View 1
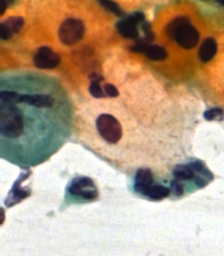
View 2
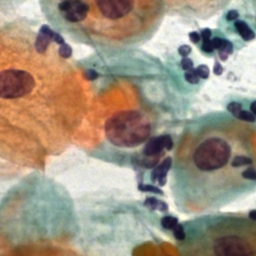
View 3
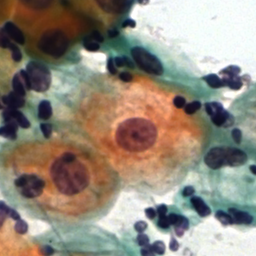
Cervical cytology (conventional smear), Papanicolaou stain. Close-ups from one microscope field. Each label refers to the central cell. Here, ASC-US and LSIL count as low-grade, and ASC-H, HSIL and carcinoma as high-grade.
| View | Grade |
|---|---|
| 1 | NILM |
| 2 | NILM |
| 3 | NILM |